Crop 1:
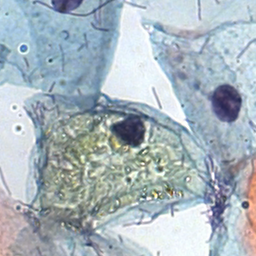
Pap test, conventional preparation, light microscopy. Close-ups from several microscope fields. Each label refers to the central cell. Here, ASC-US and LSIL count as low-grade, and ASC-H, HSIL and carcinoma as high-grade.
Seen here: negative for intraepithelial lesion or malignancy (NILM).
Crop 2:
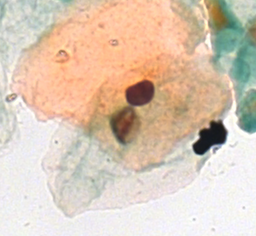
Interpretation: negative for intraepithelial lesion or malignancy (NILM).